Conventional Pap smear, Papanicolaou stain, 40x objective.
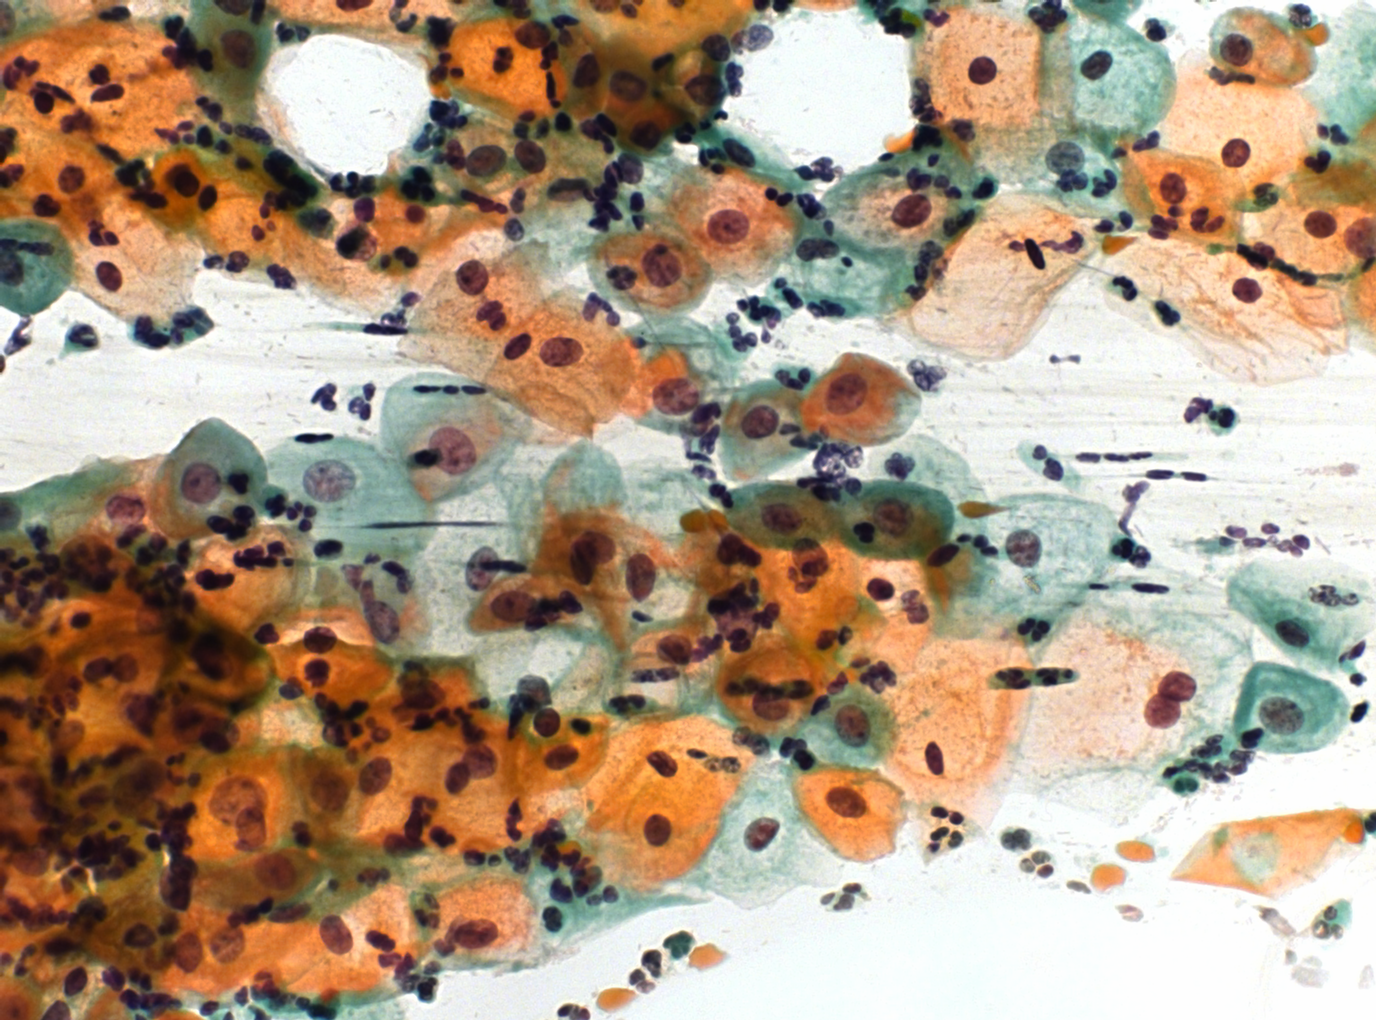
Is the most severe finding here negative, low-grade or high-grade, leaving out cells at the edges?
Low-grade (ASC-US or LSIL).
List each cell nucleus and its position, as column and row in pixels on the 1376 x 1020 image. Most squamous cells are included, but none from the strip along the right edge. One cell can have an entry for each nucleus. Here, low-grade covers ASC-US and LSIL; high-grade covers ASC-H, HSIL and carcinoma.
NILM at column 535, row 32
NILM at column 241, row 49
NILM at column 1238, row 49
NILM at column 1094, row 62
NILM at column 978, row 70
NILM at column 582, row 74
NILM at column 628, row 86
NILM at column 112, row 90
NILM at column 704, row 92
NILM at column 648, row 138
NILM at column 526, row 148
NILM at column 1238, row 150
NILM at column 1066, row 154
NILM at column 482, row 160
NILM at column 78, row 174
NILM at column 186, row 186
NILM at column 1172, row 186
NILM at column 910, row 216
NILM at column 720, row 220
NILM at column 362, row 246
NILM at column 7, row 266
NILM at column 476, row 270
NILM at column 658, row 270
NILM at column 112, row 276
NILM at column 1251, row 290
NILM at column 562, row 348
NILM at column 847, row 393
NILM at column 676, row 396
NILM at column 759, row 420
Low-grade at column 447, row 447
Low-grade at column 333, row 477
Low-grade at column 201, row 485
NILM at column 116, row 510
NILM at column 783, row 517
NILM at column 897, row 518
NILM at column 1016, row 540
NILM at column 596, row 550
NILM at column 814, row 559
NILM at column 584, row 560
NILM at column 484, row 568
NILM at column 640, row 574
NILM at column 512, row 608
NILM at column 734, row 616
NILM at column 382, row 622
NILM at column 321, row 639
NILM at column 206, row 645
NILM at column 675, row 646
NILM at column 219, row 663
NILM at column 126, row 664
NILM at column 1181, row 682
NILM at column 768, row 704
NILM at column 1166, row 709
NILM at column 850, row 720
NILM at column 544, row 724
NILM at column 562, row 754
NILM at column 936, row 756
NILM at column 476, row 758
NILM at column 656, row 762
NILM at column 456, row 776
NILM at column 372, row 778
NILM at column 134, row 790
Low-grade at column 241, row 795
NILM at column 840, row 798
NILM at column 256, row 826
NILM at column 658, row 826
NILM at column 760, row 828
NILM at column 282, row 868
NILM at column 480, row 930
NILM at column 336, row 934
NILM at column 224, row 944
Listed nuclei by grade: 66 NILM and 4 low-grade.